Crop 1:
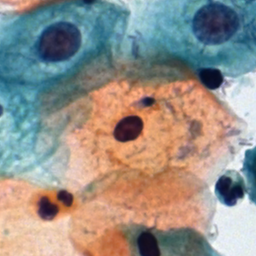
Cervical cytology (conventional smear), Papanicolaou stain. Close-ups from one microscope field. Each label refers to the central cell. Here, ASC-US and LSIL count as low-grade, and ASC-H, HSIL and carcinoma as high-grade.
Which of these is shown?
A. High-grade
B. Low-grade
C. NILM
C. NILM
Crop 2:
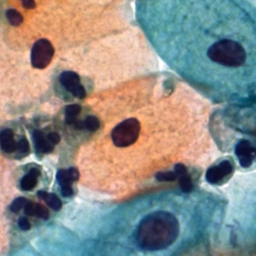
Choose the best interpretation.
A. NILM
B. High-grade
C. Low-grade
A. NILM
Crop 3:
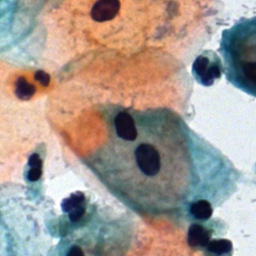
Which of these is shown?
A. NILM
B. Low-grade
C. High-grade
A. NILM